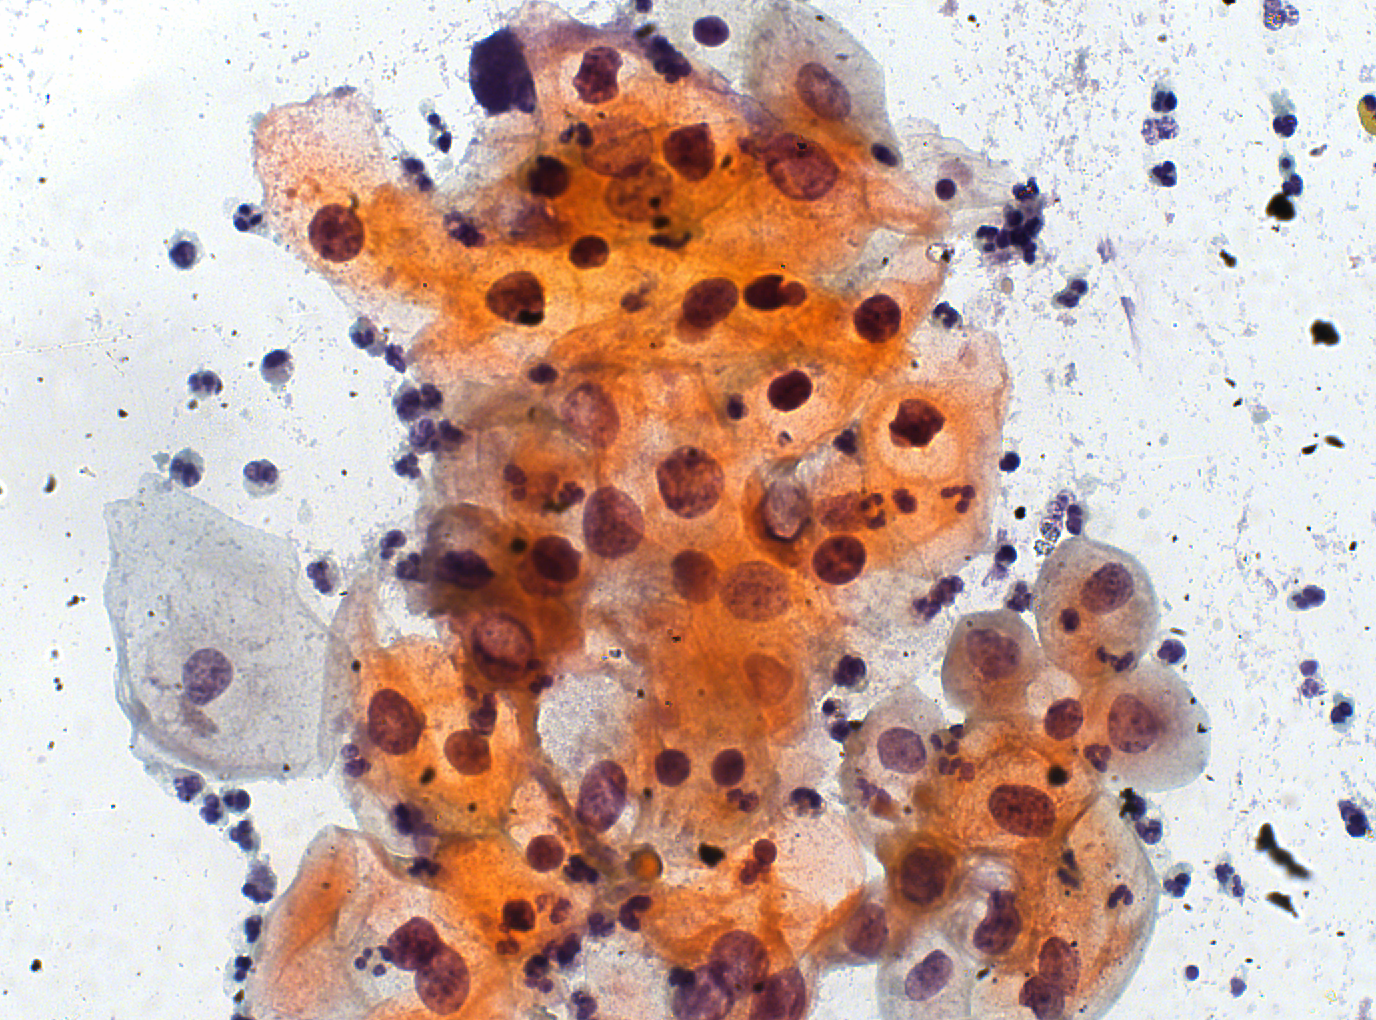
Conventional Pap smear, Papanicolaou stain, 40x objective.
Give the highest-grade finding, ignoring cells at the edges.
Low-grade (ASC-US or LSIL).
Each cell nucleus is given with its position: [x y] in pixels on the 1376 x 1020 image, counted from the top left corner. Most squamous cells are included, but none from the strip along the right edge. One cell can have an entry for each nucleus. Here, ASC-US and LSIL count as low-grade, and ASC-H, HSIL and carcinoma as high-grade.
Low-grade (ASC-US or LSIL): [499 73]; [595 78]; [824 99]; [622 138]; [692 154]; [803 160]; [545 173]; [639 190]; [342 232]; [588 257]; [519 289]; [772 290]; [704 295]; [882 317]; [794 385]; [585 414]; [917 427]; [690 485]; [784 517]; [617 520]; [555 555]; [855 561]; [702 567]; [469 575]; [1108 585]; [765 594]; [993 652]; [500 656]; [208 675]; [769 681]; [1064 717]; [399 724]; [1130 724]; [902 755]; [474 756]; [598 784]; [1018 804]; [914 871]; [993 914]; [872 934]; [415 939]; [738 954]; [1060 957]; [935 965]; [450 976]; [703 986]; [790 990]; [1047 999]
Negative for intraepithelial lesion or malignancy (NILM): [705 27]; [730 758]; [674 767]; [544 853]; [525 914]
Listed nuclei by grade: 48 low-grade and 5 NILM.